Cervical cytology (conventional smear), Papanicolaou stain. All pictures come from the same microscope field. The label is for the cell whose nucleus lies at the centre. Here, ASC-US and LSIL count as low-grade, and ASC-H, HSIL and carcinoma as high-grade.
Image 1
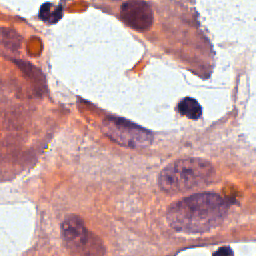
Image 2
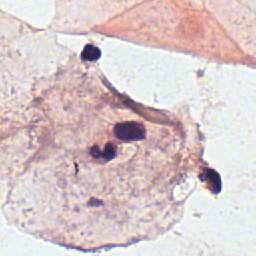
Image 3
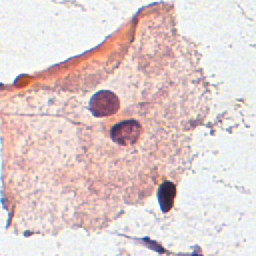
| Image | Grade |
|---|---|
| 1 | low-grade (ASC-US or LSIL) |
| 2 | NILM |
| 3 | NILM |